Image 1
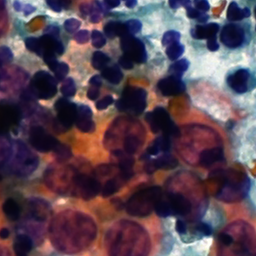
Cervical cytology (conventional smear), Papanicolaou stain.
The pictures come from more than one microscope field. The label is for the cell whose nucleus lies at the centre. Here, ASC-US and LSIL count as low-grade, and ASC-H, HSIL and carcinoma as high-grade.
{"grade": "high-grade"}
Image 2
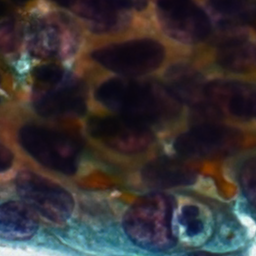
{"grade": "high-grade"}